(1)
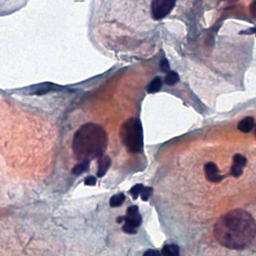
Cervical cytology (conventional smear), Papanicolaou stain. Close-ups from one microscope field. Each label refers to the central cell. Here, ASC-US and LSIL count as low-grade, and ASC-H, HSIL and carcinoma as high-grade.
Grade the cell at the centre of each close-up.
Seen here: negative (NILM).
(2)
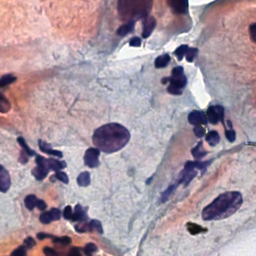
Negative (NILM).
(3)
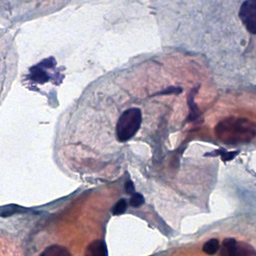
Read as negative (NILM).
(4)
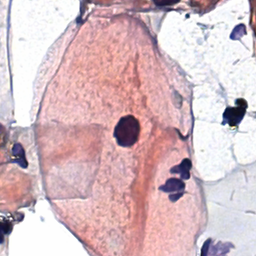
Seen here: negative (NILM).
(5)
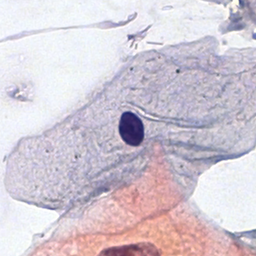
Classified as negative (NILM).